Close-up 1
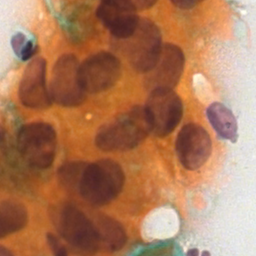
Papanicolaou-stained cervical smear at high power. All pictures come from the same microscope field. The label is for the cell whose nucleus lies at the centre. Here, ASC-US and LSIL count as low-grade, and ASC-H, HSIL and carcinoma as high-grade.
{"grade": "high-grade"}
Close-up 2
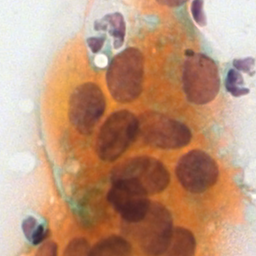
{"grade": "high-grade"}